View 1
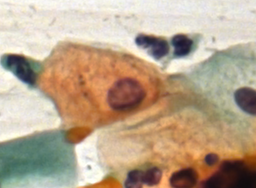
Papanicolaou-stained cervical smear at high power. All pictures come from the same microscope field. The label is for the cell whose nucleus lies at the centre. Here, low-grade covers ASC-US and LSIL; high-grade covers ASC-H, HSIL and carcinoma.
Read as negative (NILM).
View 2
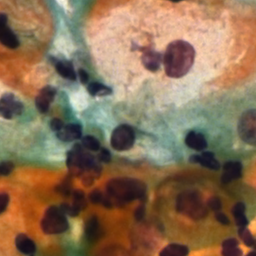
Interpretation: negative (NILM).
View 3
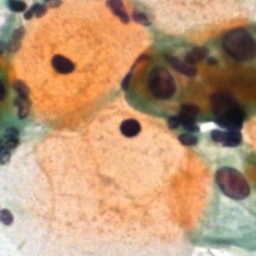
Classified as negative (NILM).